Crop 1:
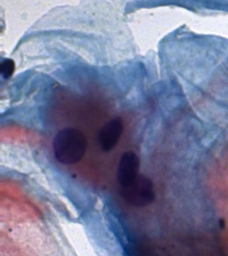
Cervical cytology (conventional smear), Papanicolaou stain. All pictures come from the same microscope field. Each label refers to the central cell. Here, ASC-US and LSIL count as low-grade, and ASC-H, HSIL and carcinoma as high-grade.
Read as negative for intraepithelial lesion or malignancy (NILM).
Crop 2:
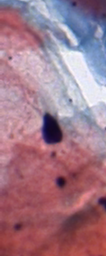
Classified as negative for intraepithelial lesion or malignancy (NILM).
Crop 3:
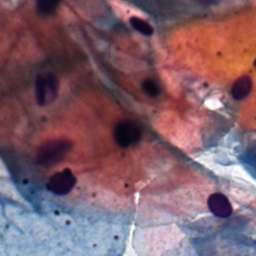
Negative for intraepithelial lesion or malignancy (NILM).